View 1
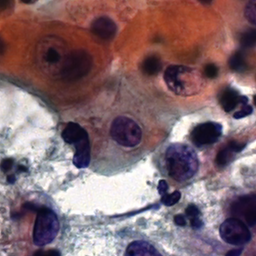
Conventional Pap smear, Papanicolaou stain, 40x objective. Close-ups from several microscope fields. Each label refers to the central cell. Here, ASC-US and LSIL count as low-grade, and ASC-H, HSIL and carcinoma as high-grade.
Seen here: low-grade range, ASC-US to LSIL.
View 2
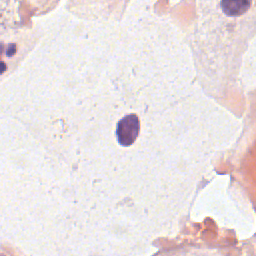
NILM.
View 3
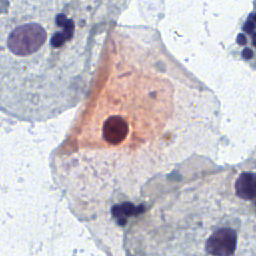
Seen here: NILM.
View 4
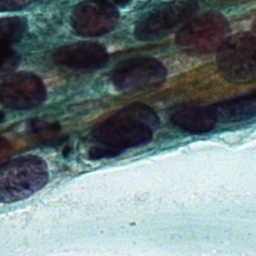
Classified as high-grade squamous abnormality (ASC-H, HSIL or carcinoma).
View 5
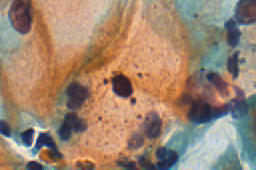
Read as NILM.
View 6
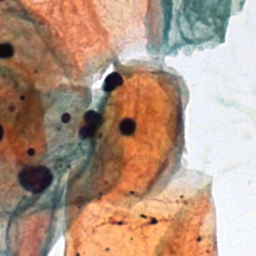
NILM.
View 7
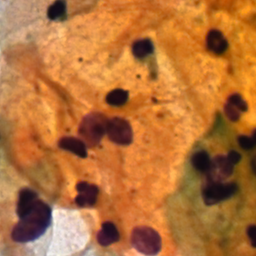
Classified as NILM.
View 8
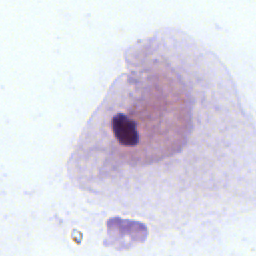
Read as NILM.